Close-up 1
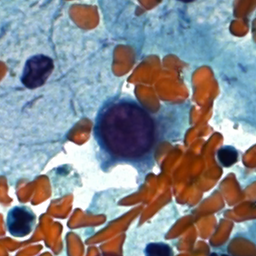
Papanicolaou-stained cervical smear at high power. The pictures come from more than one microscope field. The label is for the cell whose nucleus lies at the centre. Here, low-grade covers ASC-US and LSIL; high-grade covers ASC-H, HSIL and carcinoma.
Grade: high-grade range, ASC-H to squamous cell carcinoma
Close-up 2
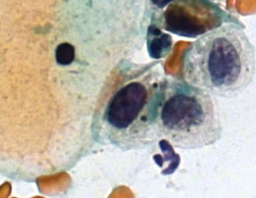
Grade: high-grade range, ASC-H to squamous cell carcinoma
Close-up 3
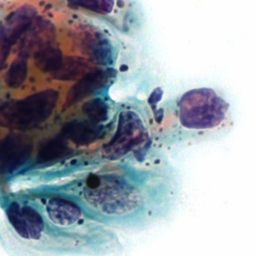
Grade: high-grade range, ASC-H to squamous cell carcinoma
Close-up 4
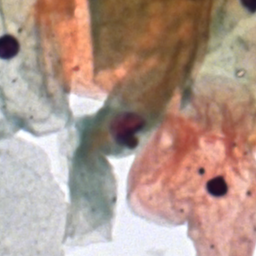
Grade: negative (NILM)